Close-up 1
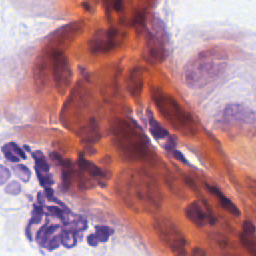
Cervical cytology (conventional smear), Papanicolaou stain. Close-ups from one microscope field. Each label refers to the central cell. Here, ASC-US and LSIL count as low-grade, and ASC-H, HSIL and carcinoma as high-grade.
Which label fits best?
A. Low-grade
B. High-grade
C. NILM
A. Low-grade
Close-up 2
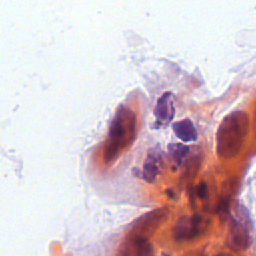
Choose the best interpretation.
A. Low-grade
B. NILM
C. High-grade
A. Low-grade
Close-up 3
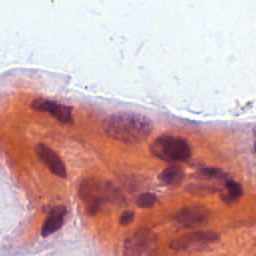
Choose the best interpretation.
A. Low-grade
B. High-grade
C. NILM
A. Low-grade